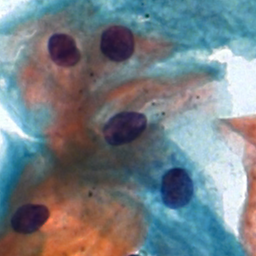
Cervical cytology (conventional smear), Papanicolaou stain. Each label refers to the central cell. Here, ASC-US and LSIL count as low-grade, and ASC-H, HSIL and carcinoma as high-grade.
Grade: negative for intraepithelial lesion or malignancy (NILM)